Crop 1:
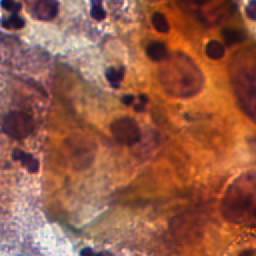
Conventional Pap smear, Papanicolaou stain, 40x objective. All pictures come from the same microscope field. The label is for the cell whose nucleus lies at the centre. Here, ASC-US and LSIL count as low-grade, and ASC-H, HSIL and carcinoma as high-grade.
Interpretation: negative for intraepithelial lesion or malignancy (NILM).
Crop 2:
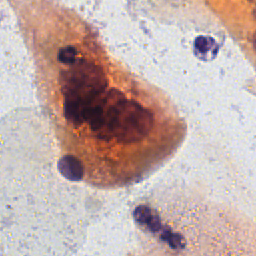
Read as low-grade range, ASC-US to LSIL.
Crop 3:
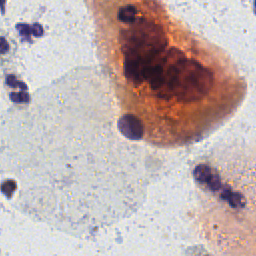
Seen here: negative for intraepithelial lesion or malignancy (NILM).
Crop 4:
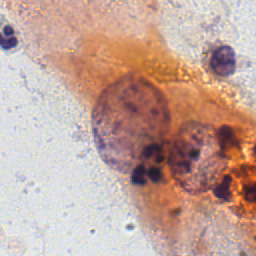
Low-grade range, ASC-US to LSIL.
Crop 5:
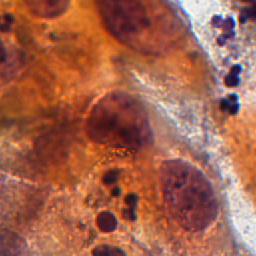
Seen here: low-grade range, ASC-US to LSIL.